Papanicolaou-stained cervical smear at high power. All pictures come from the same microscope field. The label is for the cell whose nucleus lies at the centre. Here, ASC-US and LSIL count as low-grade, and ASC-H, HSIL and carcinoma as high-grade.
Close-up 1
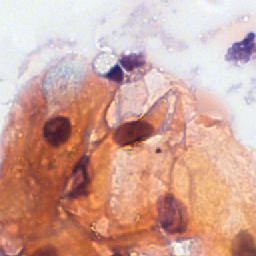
Classified as negative (NILM).
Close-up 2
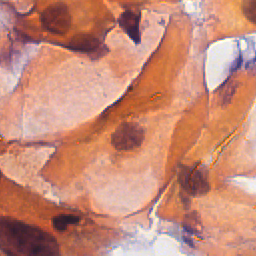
Read as negative (NILM).
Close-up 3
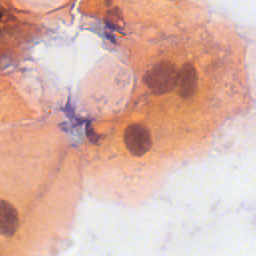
Seen here: negative (NILM).
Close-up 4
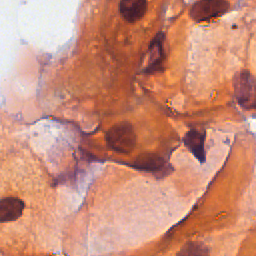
Interpretation: negative (NILM).
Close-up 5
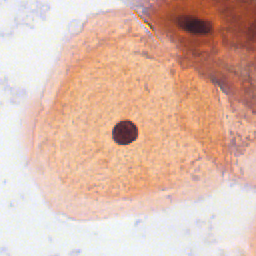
Interpretation: negative (NILM).